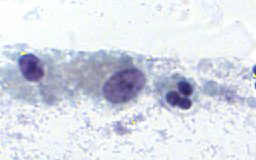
Pap test, conventional preparation, light microscopy.
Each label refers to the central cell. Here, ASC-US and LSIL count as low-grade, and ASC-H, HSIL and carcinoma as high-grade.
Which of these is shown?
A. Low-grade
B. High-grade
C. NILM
C. NILM